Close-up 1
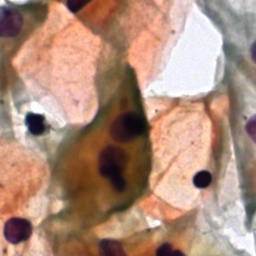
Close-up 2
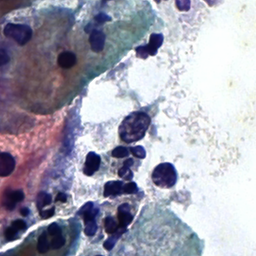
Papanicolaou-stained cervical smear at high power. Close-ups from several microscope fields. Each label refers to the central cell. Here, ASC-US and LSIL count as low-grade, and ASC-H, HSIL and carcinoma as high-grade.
Close-up 1: NILM
Close-up 2: NILM